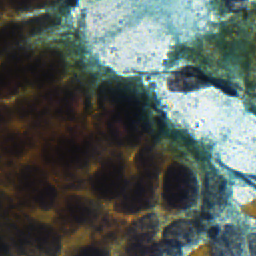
Papanicolaou-stained cervical smear at high power.
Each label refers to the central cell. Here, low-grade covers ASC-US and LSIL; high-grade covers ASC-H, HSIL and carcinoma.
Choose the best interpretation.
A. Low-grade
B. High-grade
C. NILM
B. High-grade